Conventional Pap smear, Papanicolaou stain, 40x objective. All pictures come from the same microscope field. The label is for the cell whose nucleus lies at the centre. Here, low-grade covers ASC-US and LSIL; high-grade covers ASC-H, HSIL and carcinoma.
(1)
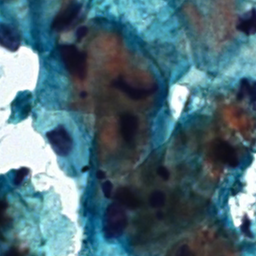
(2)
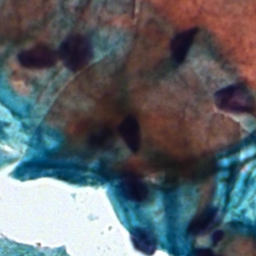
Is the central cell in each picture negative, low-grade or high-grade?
Image 1: negative (NILM)
Image 2: negative (NILM)